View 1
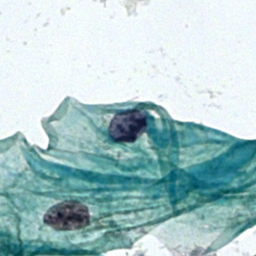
Papanicolaou-stained cervical smear at high power.
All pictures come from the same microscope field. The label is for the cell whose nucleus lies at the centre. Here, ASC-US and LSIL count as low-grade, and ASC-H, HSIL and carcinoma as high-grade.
{"grade": "NILM"}
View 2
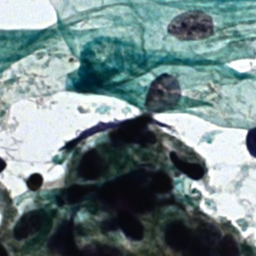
{"grade": "high-grade"}
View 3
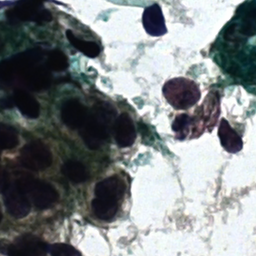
{"grade": "high-grade"}